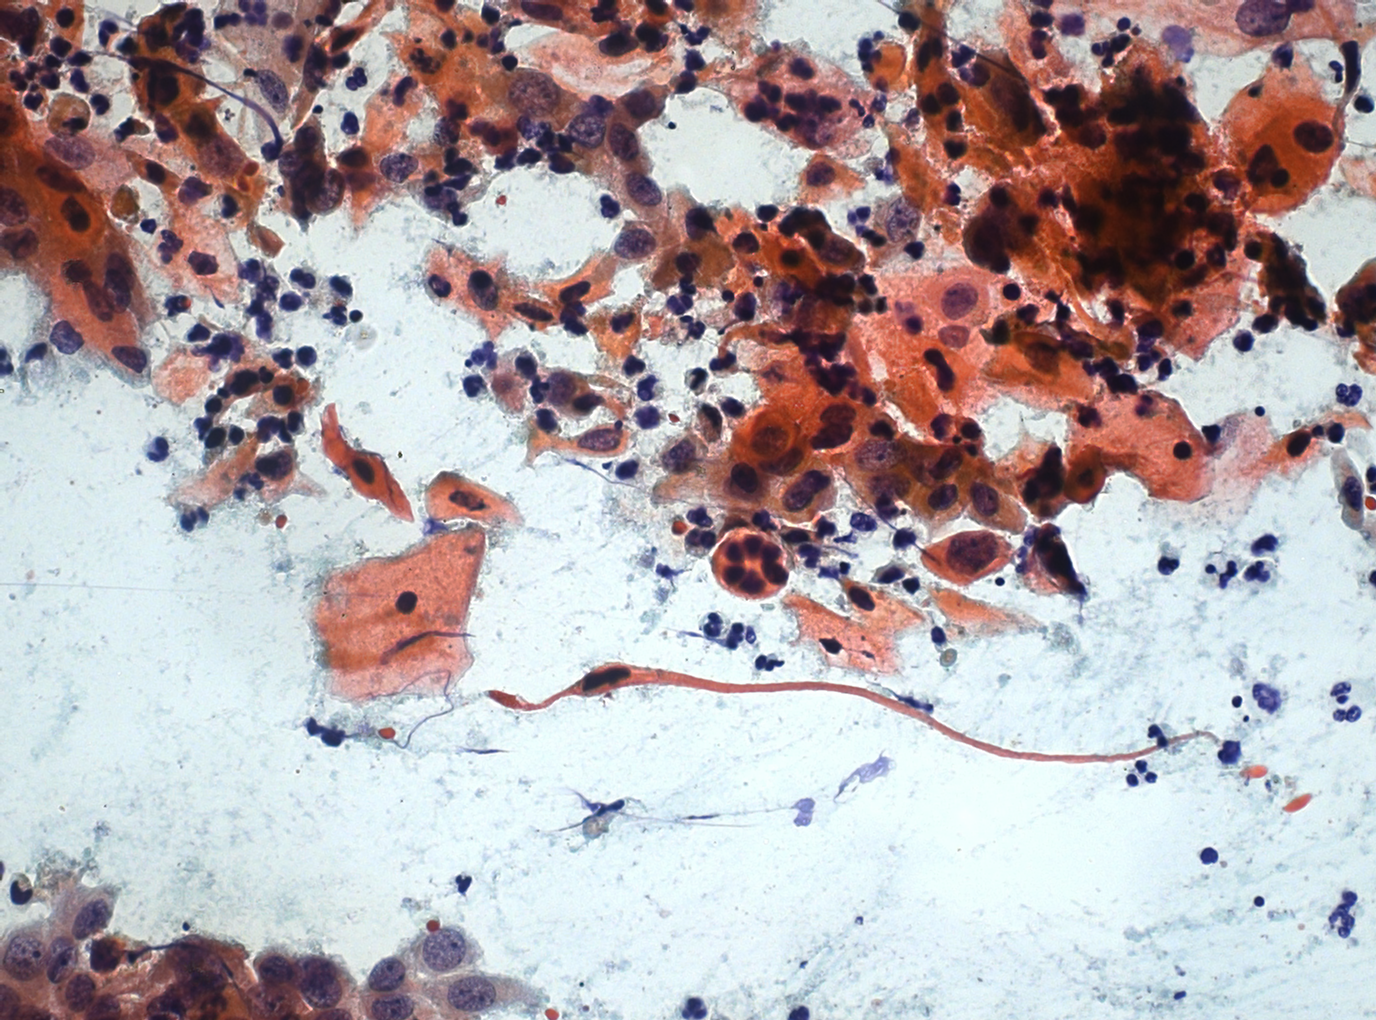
Conventional Pap smear, Papanicolaou stain, 40x objective.
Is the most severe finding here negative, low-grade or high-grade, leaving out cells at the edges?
High-grade range, ASC-H to squamous cell carcinoma.
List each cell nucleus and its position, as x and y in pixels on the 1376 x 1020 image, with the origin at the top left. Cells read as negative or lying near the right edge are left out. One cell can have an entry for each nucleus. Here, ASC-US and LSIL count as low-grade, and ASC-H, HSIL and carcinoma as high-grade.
High-grade (ASC-H or worse): x=317, y=67; x=536, y=88; x=637, y=104; x=594, y=127; x=637, y=142; x=402, y=161; x=648, y=192; x=322, y=193; x=903, y=220; x=638, y=245; x=840, y=248; x=532, y=312; x=774, y=337; x=68, y=338; x=131, y=357; x=836, y=414; x=829, y=434; x=599, y=437; x=872, y=450; x=792, y=462; x=946, y=463; x=279, y=464; x=363, y=467; x=889, y=487; x=941, y=495; x=986, y=499; x=973, y=556; x=601, y=678
Low-grade (ASC-US or LSIL): x=1010, y=92; x=814, y=121; x=76, y=148; x=219, y=160; x=60, y=178; x=80, y=218; x=1007, y=220; x=212, y=265; x=122, y=272; x=124, y=292; x=103, y=293; x=483, y=293; x=468, y=499